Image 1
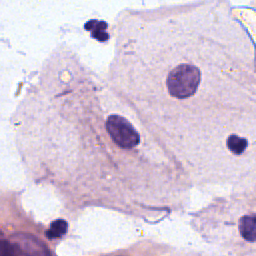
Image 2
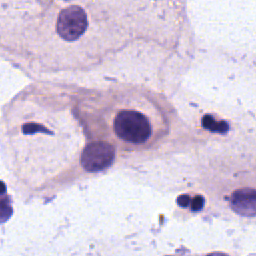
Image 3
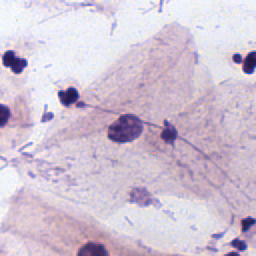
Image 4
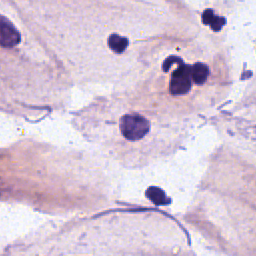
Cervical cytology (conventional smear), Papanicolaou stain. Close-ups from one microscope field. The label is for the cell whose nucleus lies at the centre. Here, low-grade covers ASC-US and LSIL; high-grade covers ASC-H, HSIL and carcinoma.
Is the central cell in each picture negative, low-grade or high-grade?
Image 1: negative (NILM)
Image 2: negative (NILM)
Image 3: negative (NILM)
Image 4: negative (NILM)